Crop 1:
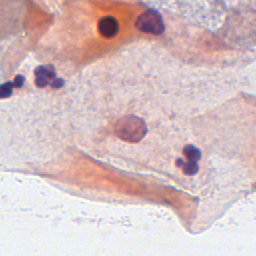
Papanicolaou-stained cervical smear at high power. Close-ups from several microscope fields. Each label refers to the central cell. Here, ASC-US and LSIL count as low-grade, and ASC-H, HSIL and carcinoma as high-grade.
Read as NILM.
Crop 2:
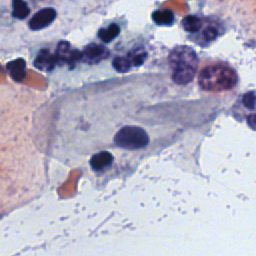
Interpretation: NILM.
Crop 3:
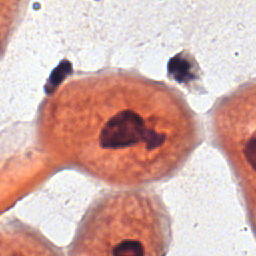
Classified as low-grade (ASC-US or LSIL).